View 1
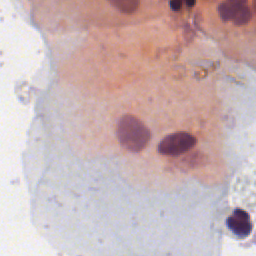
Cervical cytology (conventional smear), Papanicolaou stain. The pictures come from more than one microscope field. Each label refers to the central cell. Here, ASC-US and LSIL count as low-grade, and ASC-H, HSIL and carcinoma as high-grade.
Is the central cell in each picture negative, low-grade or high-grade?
Negative (NILM).
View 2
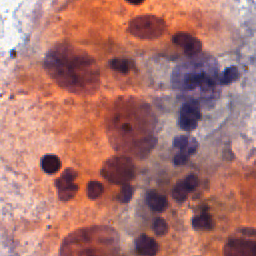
Interpretation: atypical or low-grade squamous change (ASC-US or LSIL).
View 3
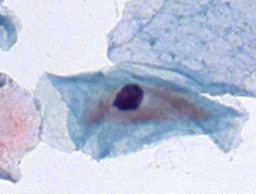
Interpretation: negative (NILM).
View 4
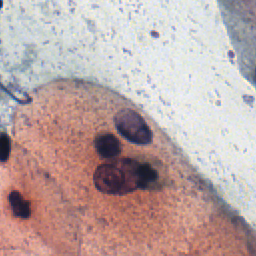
Interpretation: negative (NILM).